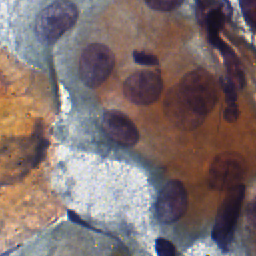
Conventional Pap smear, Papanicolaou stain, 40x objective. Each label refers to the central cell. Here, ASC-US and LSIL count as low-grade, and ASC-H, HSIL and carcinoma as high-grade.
Grade: low-grade (ASC-US or LSIL)